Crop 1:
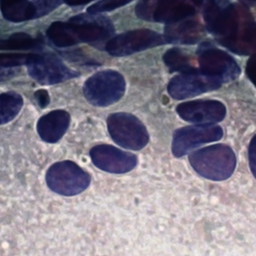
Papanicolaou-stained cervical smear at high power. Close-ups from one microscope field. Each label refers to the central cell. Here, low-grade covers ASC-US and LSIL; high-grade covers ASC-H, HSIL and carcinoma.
Read as high-grade (ASC-H or worse).
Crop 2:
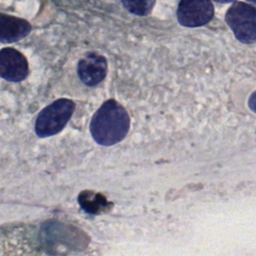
Seen here: high-grade (ASC-H or worse).
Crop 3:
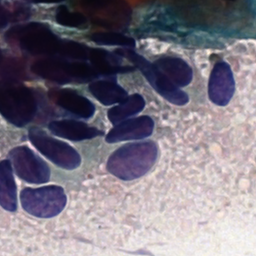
Read as high-grade (ASC-H or worse).
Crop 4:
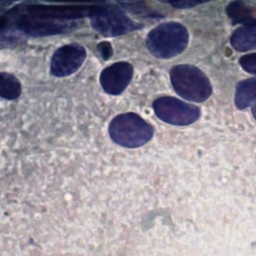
High-grade (ASC-H or worse).
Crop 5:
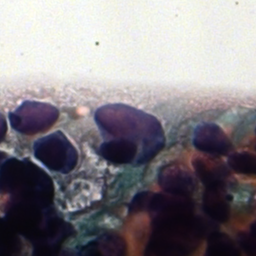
High-grade (ASC-H or worse).